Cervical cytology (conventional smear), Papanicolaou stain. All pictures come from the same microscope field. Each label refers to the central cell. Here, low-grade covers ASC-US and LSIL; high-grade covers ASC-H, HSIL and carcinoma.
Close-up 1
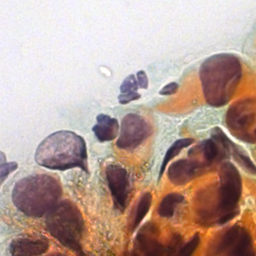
{"grade": "high-grade"}
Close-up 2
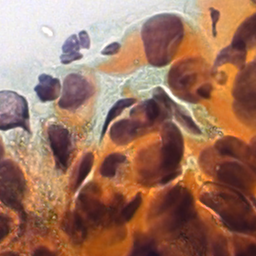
{"grade": "high-grade"}
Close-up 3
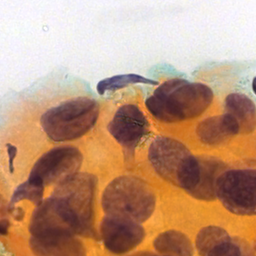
{"grade": "high-grade"}
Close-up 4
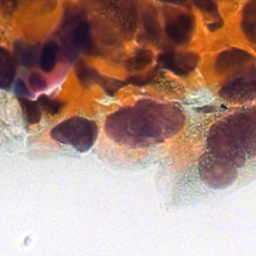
{"grade": "high-grade"}
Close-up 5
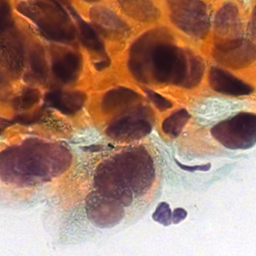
{"grade": "high-grade"}
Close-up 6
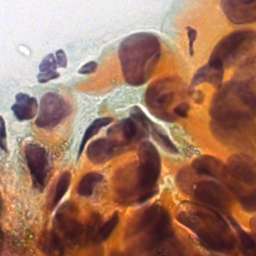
{"grade": "high-grade"}
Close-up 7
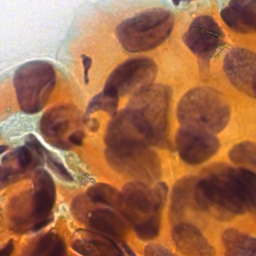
{"grade": "high-grade"}
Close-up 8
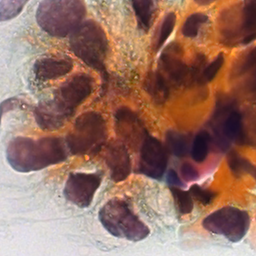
{"grade": "high-grade"}